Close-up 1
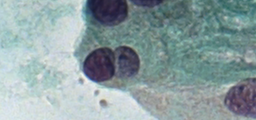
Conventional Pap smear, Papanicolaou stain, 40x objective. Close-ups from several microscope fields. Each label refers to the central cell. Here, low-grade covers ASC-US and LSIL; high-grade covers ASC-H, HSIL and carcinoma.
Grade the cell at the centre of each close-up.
Low-grade (ASC-US or LSIL).
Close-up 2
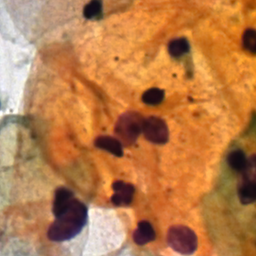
Classified as NILM.
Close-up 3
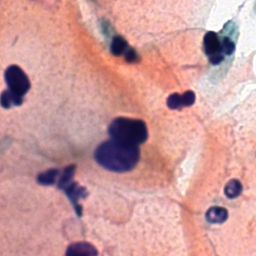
Read as low-grade (ASC-US or LSIL).
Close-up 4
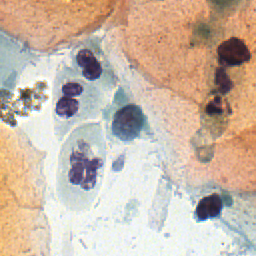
Classified as NILM.